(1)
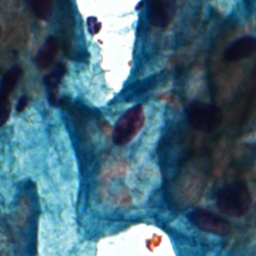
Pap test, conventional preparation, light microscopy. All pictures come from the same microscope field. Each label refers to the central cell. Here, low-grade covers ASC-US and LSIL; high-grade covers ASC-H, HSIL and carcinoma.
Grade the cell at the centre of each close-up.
Negative for intraepithelial lesion or malignancy (NILM).
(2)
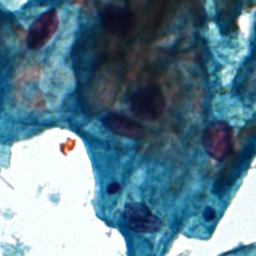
Seen here: negative for intraepithelial lesion or malignancy (NILM).
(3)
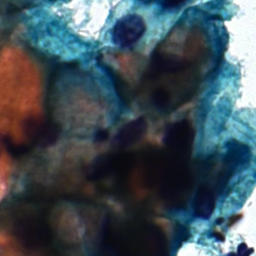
Seen here: negative for intraepithelial lesion or malignancy (NILM).
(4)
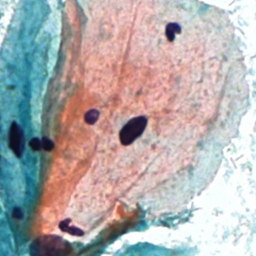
Negative for intraepithelial lesion or malignancy (NILM).
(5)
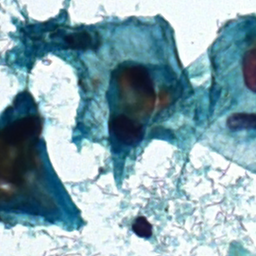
Negative for intraepithelial lesion or malignancy (NILM).